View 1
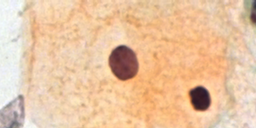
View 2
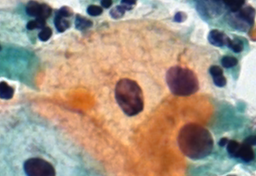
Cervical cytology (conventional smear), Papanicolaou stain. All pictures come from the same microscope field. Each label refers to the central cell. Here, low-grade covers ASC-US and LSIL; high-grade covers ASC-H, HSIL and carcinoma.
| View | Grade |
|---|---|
| 1 | NILM |
| 2 | NILM |